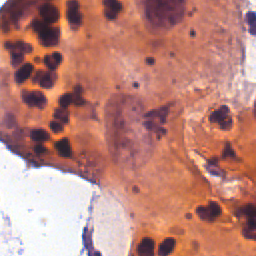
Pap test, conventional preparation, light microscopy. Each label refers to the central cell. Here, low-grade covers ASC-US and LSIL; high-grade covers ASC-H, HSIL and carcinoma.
Classified as low-grade.